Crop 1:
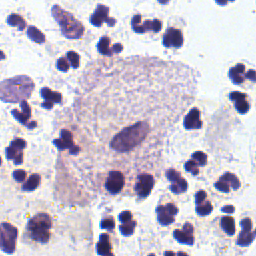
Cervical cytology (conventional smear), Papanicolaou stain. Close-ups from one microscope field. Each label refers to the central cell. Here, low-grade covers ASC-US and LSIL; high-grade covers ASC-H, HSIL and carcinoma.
Read as negative (NILM).
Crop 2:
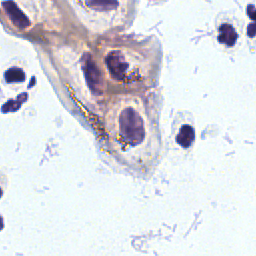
Low-grade (ASC-US or LSIL).